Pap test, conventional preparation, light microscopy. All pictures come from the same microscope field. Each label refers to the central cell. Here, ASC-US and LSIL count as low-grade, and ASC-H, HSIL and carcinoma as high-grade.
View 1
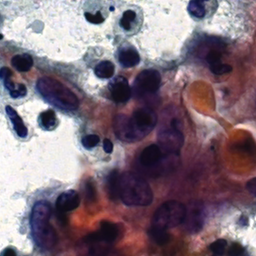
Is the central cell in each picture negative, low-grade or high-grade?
Classified as high-grade squamous abnormality (ASC-H, HSIL or carcinoma).
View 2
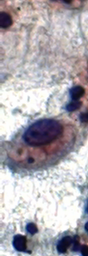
Interpretation: high-grade squamous abnormality (ASC-H, HSIL or carcinoma).
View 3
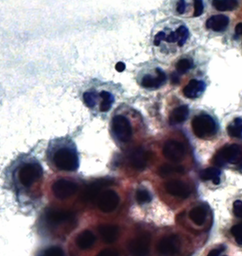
Interpretation: high-grade squamous abnormality (ASC-H, HSIL or carcinoma).
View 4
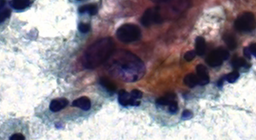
Interpretation: high-grade squamous abnormality (ASC-H, HSIL or carcinoma).